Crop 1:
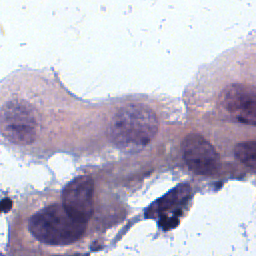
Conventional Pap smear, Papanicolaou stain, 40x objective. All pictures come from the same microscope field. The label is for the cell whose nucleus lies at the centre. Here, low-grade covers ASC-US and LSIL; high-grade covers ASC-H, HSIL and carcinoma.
Interpretation: high-grade (ASC-H or worse).
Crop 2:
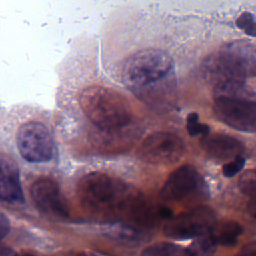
Seen here: high-grade (ASC-H or worse).